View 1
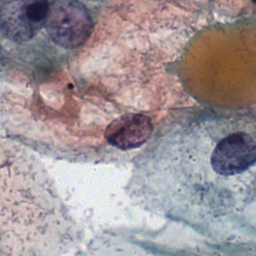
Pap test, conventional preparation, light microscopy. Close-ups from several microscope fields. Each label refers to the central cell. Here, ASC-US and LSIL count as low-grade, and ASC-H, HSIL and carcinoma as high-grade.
Grade: low-grade range, ASC-US to LSIL
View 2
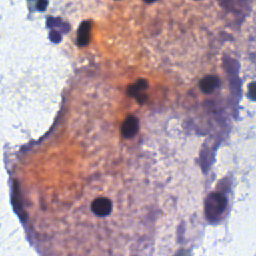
Grade: negative (NILM)
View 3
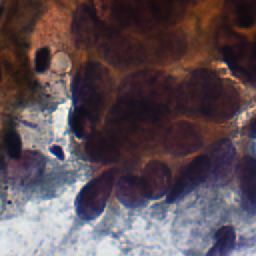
Grade: high-grade range, ASC-H to squamous cell carcinoma
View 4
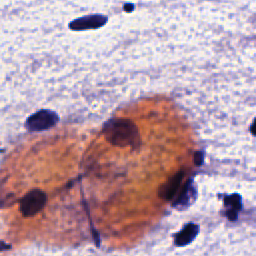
Grade: negative (NILM)
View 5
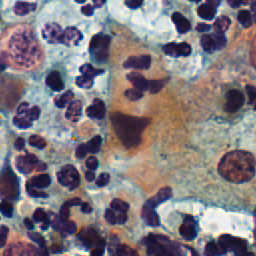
Grade: negative (NILM)